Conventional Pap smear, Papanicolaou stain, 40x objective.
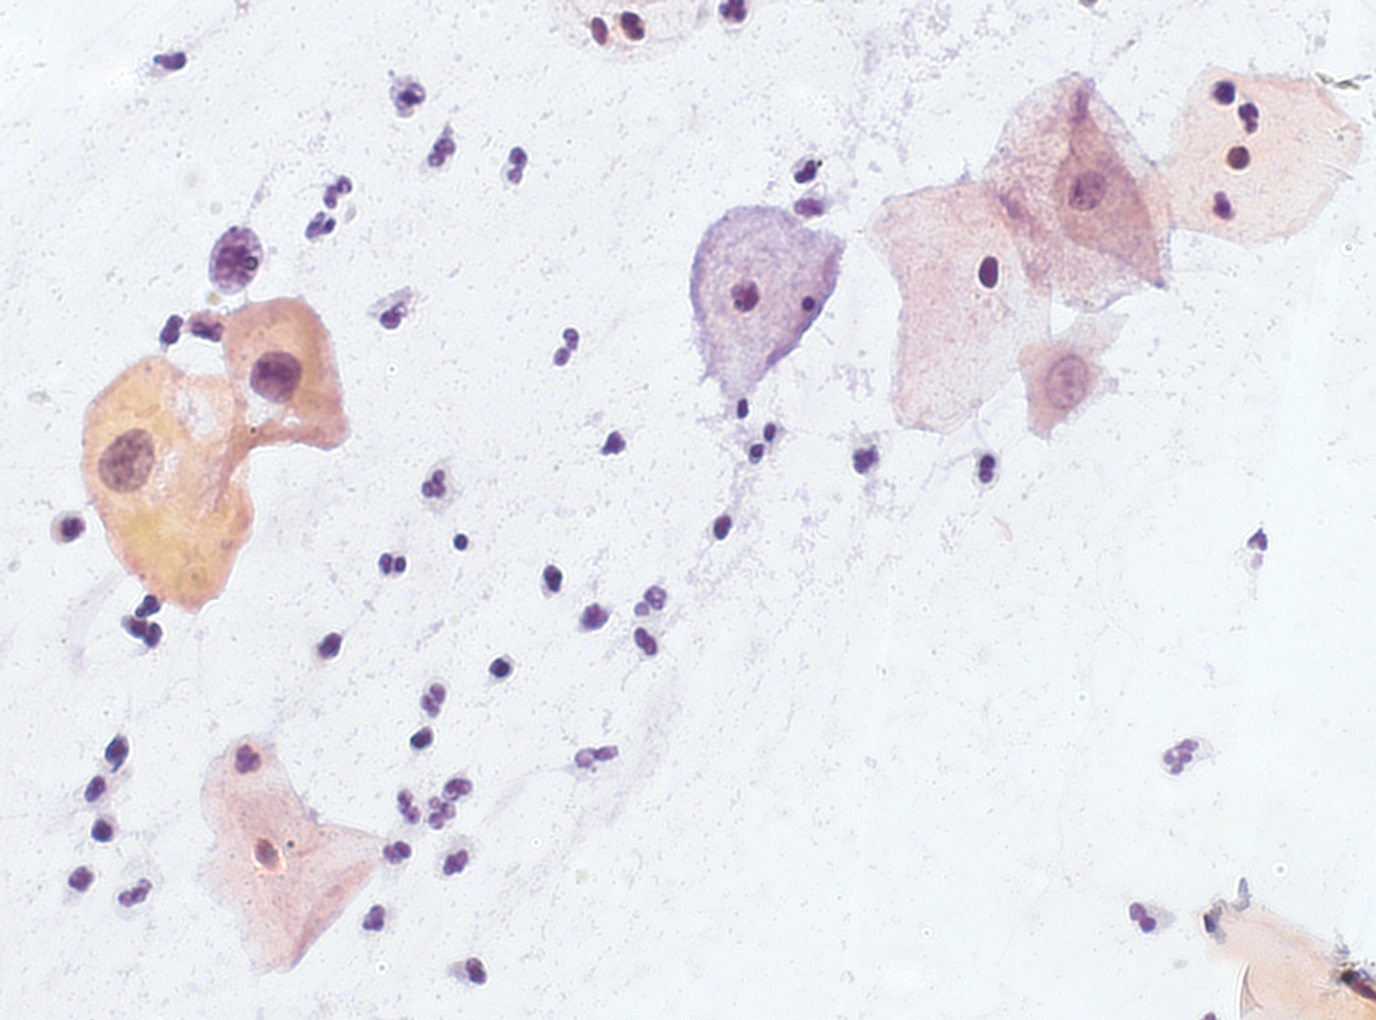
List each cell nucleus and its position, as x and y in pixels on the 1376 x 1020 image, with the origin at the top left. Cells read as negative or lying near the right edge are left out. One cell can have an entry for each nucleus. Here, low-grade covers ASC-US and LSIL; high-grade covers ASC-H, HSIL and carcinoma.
Low-grade (ASC-US or LSIL): x=278, y=371; x=125, y=461
Most severe finding listed: low-grade range, ASC-US to LSIL.